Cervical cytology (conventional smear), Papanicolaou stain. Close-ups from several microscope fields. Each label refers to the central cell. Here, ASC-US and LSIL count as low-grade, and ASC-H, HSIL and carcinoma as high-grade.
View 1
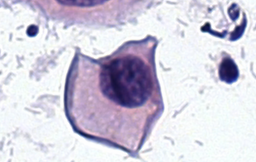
Interpretation: low-grade.
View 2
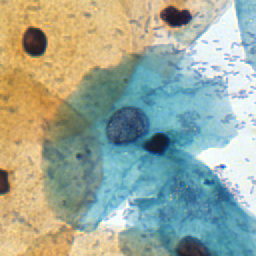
NILM.
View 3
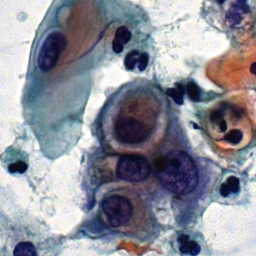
Interpretation: high-grade squamous abnormality (ASC-H, HSIL or carcinoma).